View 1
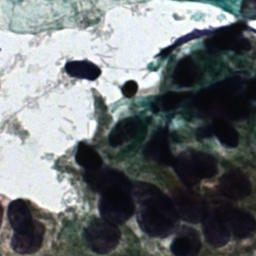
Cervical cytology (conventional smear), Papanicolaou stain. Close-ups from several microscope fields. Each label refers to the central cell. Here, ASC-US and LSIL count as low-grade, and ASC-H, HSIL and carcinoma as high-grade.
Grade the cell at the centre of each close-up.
Interpretation: high-grade squamous abnormality (ASC-H, HSIL or carcinoma).
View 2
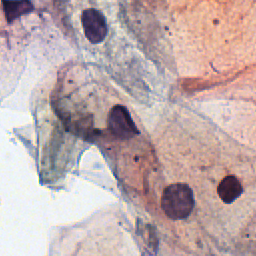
NILM.
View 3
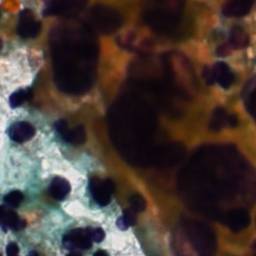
Interpretation: high-grade squamous abnormality (ASC-H, HSIL or carcinoma).